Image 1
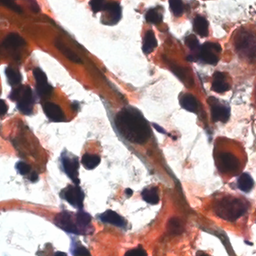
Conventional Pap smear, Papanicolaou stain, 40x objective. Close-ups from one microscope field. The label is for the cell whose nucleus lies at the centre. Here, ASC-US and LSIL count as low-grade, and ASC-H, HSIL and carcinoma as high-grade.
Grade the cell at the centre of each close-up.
Read as high-grade range, ASC-H to squamous cell carcinoma.
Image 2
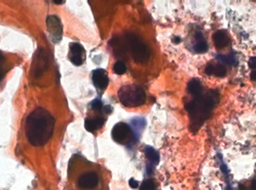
Interpretation: high-grade range, ASC-H to squamous cell carcinoma.
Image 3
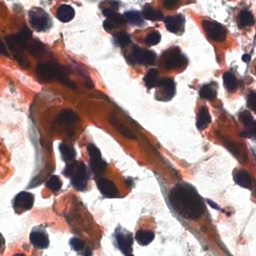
Seen here: high-grade range, ASC-H to squamous cell carcinoma.
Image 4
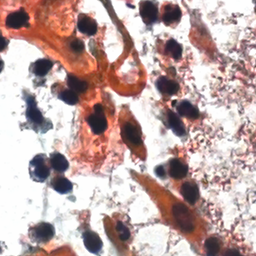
Seen here: high-grade range, ASC-H to squamous cell carcinoma.
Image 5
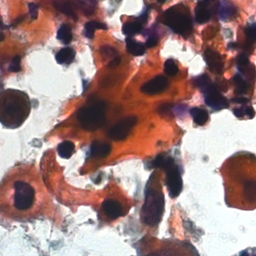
Atypical or low-grade squamous change (ASC-US or LSIL).